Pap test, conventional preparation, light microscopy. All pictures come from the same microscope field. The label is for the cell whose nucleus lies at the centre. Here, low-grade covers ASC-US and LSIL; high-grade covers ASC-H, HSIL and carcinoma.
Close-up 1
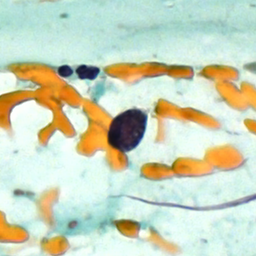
Read as high-grade squamous abnormality (ASC-H, HSIL or carcinoma).
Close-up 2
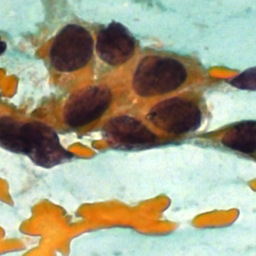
Classified as high-grade squamous abnormality (ASC-H, HSIL or carcinoma).
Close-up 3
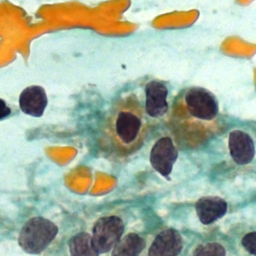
High-grade squamous abnormality (ASC-H, HSIL or carcinoma).
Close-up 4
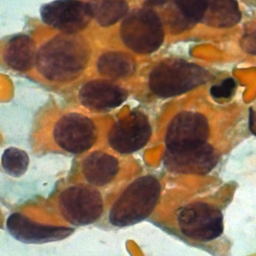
Seen here: high-grade squamous abnormality (ASC-H, HSIL or carcinoma).
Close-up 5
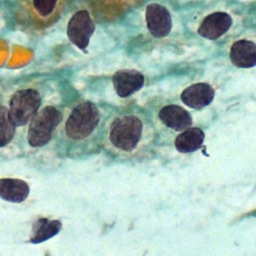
Interpretation: negative (NILM).